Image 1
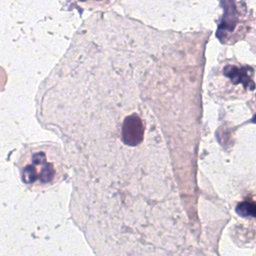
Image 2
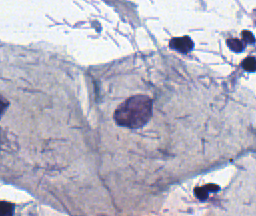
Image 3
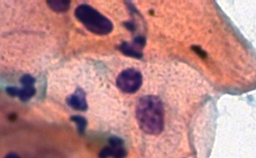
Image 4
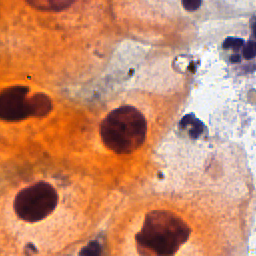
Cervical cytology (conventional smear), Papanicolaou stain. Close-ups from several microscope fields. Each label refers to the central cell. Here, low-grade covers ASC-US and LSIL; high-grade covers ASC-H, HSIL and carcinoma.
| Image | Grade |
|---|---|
| 1 | negative (NILM) |
| 2 | negative (NILM) |
| 3 | negative (NILM) |
| 4 | low-grade (ASC-US or LSIL) |